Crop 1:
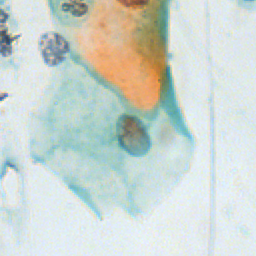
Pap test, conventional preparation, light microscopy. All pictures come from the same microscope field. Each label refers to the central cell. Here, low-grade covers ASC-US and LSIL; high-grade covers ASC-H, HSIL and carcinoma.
Read as negative for intraepithelial lesion or malignancy (NILM).
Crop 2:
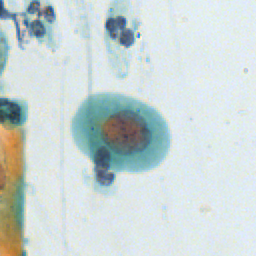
Read as high-grade (ASC-H or worse).
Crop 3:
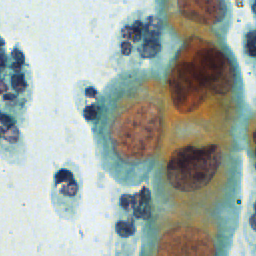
Read as high-grade (ASC-H or worse).
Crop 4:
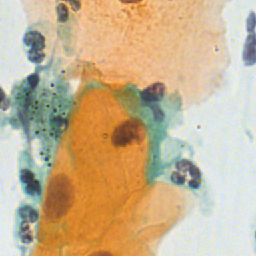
Negative for intraepithelial lesion or malignancy (NILM).
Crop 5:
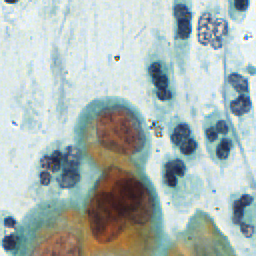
Read as high-grade (ASC-H or worse).